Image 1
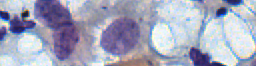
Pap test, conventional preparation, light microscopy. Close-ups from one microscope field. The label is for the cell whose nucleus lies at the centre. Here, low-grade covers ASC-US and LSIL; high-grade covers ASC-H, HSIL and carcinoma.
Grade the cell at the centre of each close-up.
Seen here: NILM.
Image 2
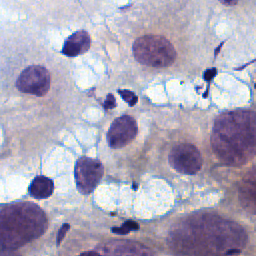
Classified as NILM.
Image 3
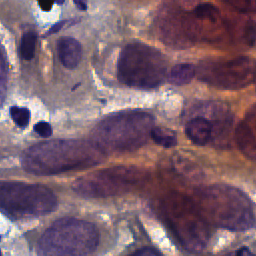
Classified as high-grade (ASC-H or worse).
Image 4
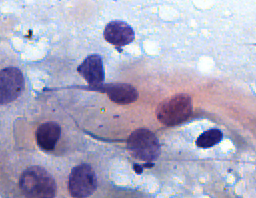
NILM.